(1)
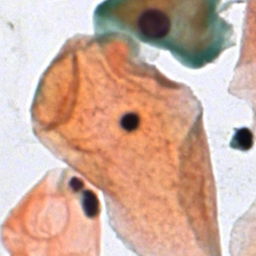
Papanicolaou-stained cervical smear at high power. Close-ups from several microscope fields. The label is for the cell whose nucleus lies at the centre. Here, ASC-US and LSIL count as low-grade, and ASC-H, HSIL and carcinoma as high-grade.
Read as negative (NILM).
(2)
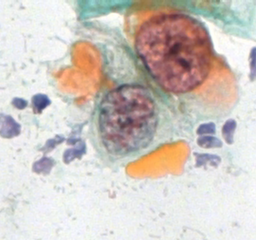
High-grade squamous abnormality (ASC-H, HSIL or carcinoma).
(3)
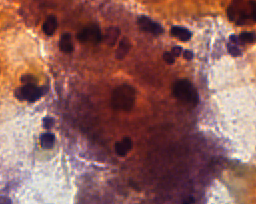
Negative (NILM).
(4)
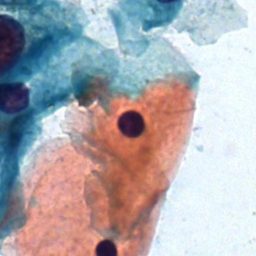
Negative (NILM).